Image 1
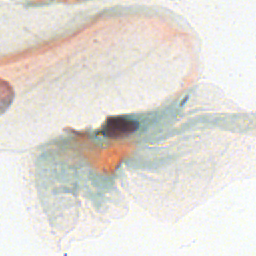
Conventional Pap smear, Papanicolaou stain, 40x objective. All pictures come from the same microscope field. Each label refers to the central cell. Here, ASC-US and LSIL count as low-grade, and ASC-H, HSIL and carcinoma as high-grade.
Classified as negative for intraepithelial lesion or malignancy (NILM).
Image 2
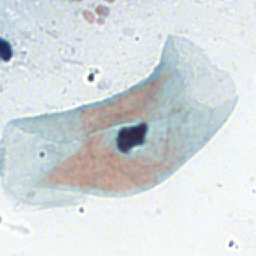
Seen here: negative for intraepithelial lesion or malignancy (NILM).
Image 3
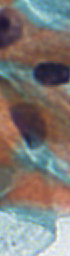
Negative for intraepithelial lesion or malignancy (NILM).
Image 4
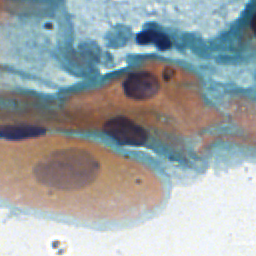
Classified as negative for intraepithelial lesion or malignancy (NILM).